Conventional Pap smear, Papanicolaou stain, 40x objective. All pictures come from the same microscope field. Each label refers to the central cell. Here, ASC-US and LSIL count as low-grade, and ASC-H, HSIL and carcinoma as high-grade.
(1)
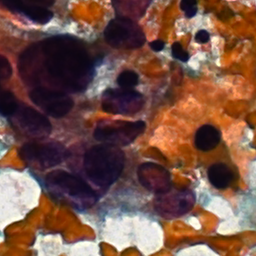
Read as high-grade squamous abnormality (ASC-H, HSIL or carcinoma).
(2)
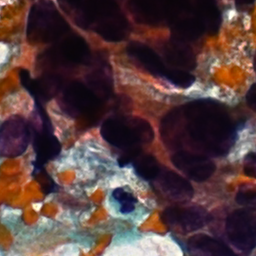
Classified as high-grade squamous abnormality (ASC-H, HSIL or carcinoma).
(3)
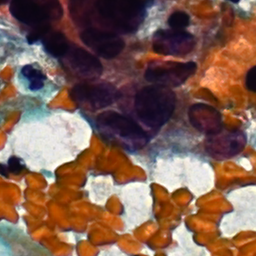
Read as high-grade squamous abnormality (ASC-H, HSIL or carcinoma).
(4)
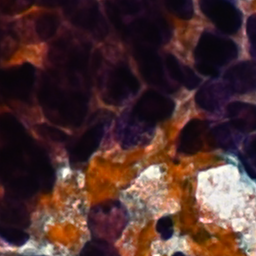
Seen here: high-grade squamous abnormality (ASC-H, HSIL or carcinoma).
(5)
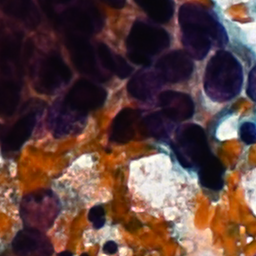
Interpretation: high-grade squamous abnormality (ASC-H, HSIL or carcinoma).